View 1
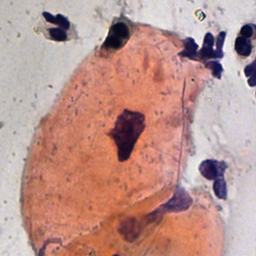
Cervical cytology (conventional smear), Papanicolaou stain.
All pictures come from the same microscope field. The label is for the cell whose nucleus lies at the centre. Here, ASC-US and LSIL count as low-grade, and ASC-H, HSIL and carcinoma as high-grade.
Read as low-grade.
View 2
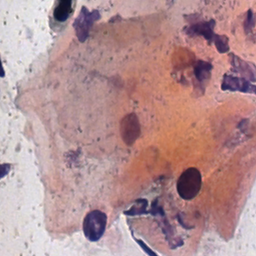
Interpretation: negative for intraepithelial lesion or malignancy (NILM).
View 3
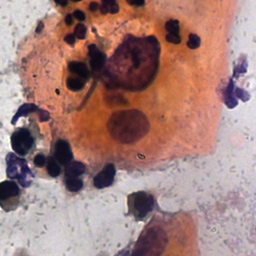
Read as negative for intraepithelial lesion or malignancy (NILM).
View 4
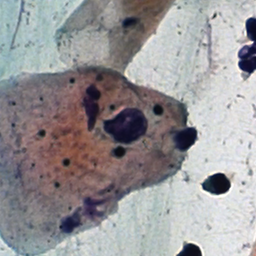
Seen here: low-grade.